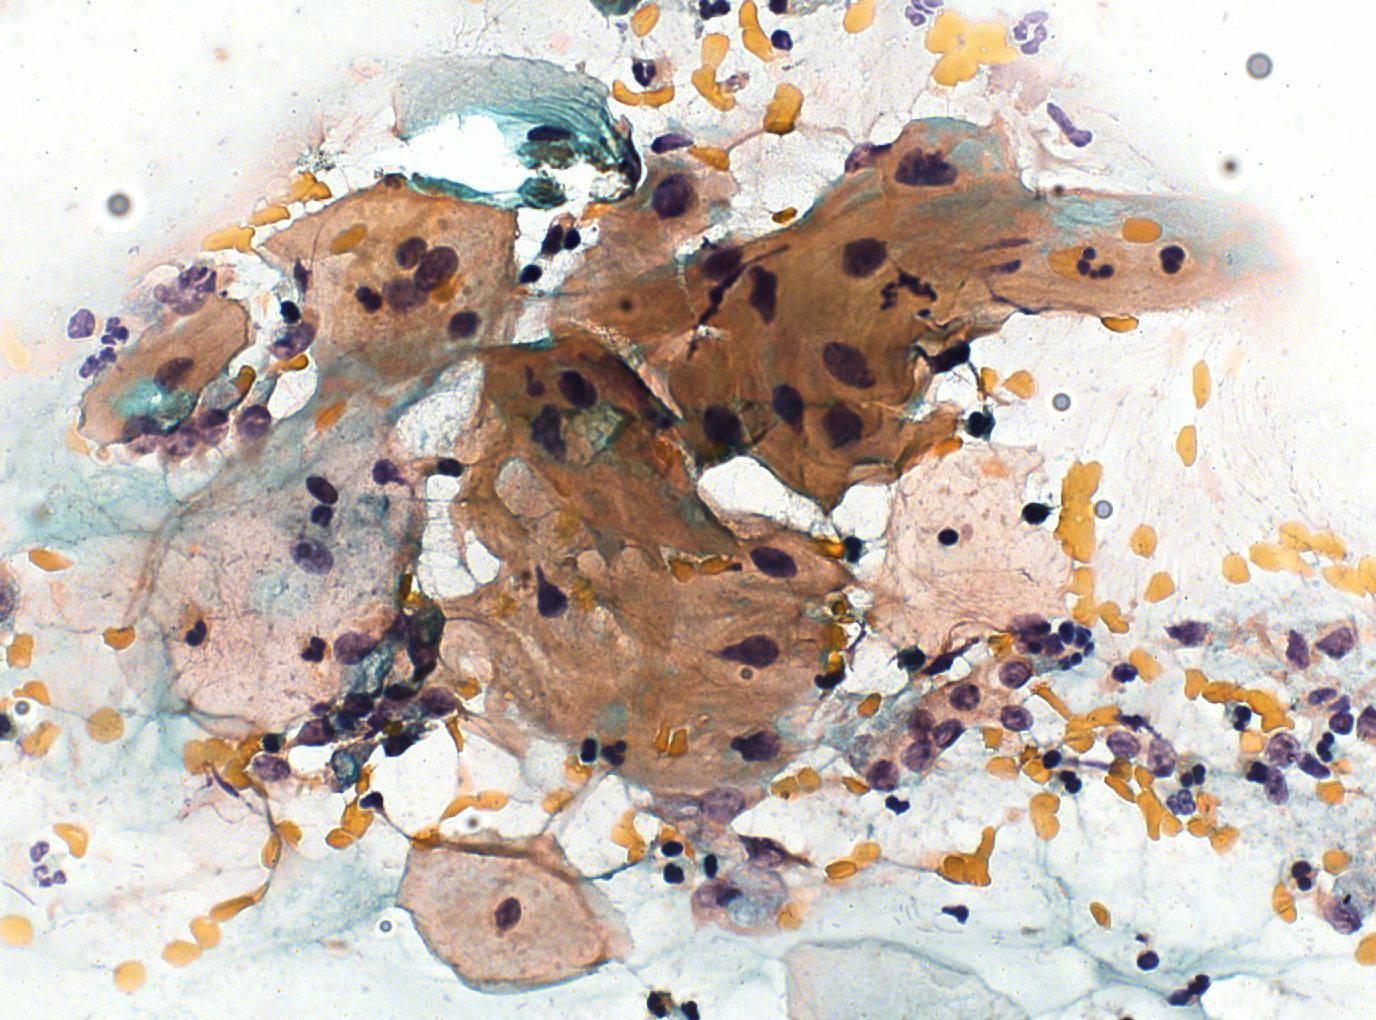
Pap test, conventional preparation, light microscopy.
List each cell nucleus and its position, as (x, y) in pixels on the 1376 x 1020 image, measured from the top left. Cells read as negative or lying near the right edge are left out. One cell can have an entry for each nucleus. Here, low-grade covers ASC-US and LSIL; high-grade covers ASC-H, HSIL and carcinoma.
Low-grade range, ASC-US to LSIL: (913, 165); (943, 179); (668, 192); (859, 259); (725, 263); (765, 293); (848, 364); (572, 395); (789, 400); (722, 423); (547, 424); (843, 425); (769, 562); (543, 597); (757, 644); (755, 746)
Highest grade among these cells: low-grade (ASC-US or LSIL).